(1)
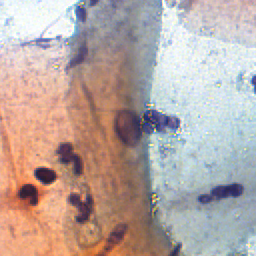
Conventional Pap smear, Papanicolaou stain, 40x objective.
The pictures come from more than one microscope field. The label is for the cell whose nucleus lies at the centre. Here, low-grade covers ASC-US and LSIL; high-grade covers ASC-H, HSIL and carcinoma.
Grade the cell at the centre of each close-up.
Read as NILM.
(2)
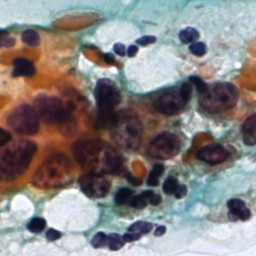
Classified as high-grade squamous abnormality (ASC-H, HSIL or carcinoma).
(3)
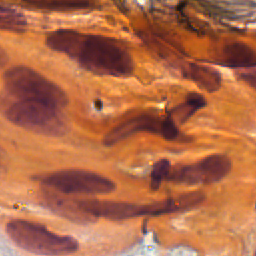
Classified as atypical or low-grade squamous change (ASC-US or LSIL).
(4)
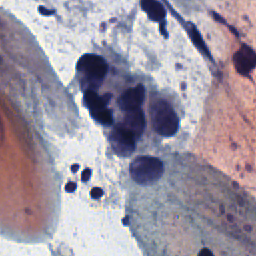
NILM.
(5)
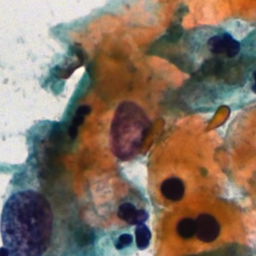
Interpretation: atypical or low-grade squamous change (ASC-US or LSIL).